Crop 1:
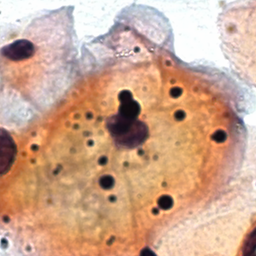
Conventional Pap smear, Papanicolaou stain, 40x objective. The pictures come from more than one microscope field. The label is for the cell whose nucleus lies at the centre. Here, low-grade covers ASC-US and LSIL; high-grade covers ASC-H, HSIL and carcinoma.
Classified as negative (NILM).
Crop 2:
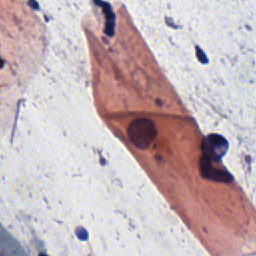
Classified as negative (NILM).
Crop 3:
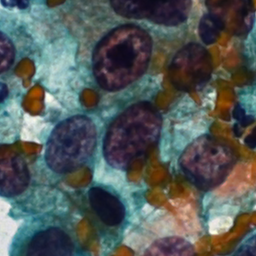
High-grade range, ASC-H to squamous cell carcinoma.
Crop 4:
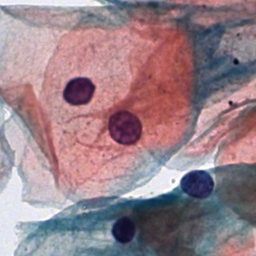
Interpretation: negative (NILM).
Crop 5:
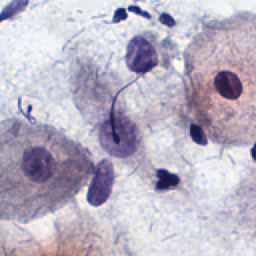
Classified as negative (NILM).
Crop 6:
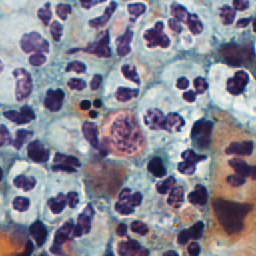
Interpretation: negative (NILM).
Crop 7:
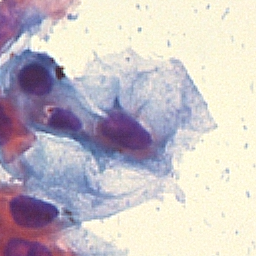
Low-grade range, ASC-US to LSIL.
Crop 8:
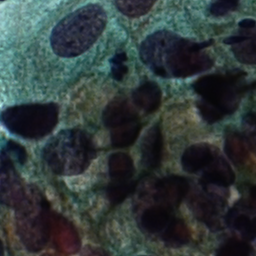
High-grade range, ASC-H to squamous cell carcinoma.